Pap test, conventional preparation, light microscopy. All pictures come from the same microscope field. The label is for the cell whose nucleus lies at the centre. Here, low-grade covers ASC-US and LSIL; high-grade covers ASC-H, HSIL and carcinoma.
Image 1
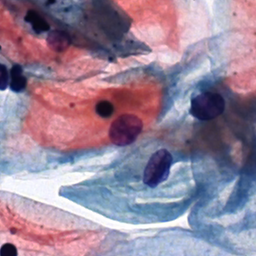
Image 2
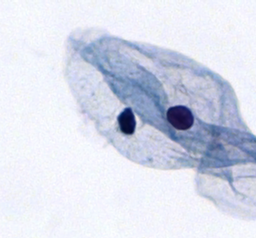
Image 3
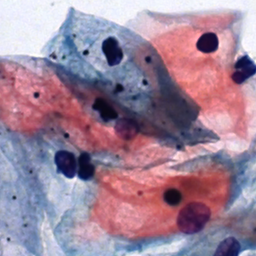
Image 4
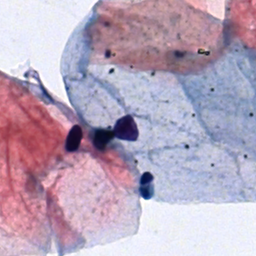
Image 1: negative for intraepithelial lesion or malignancy (NILM)
Image 2: negative for intraepithelial lesion or malignancy (NILM)
Image 3: negative for intraepithelial lesion or malignancy (NILM)
Image 4: negative for intraepithelial lesion or malignancy (NILM)